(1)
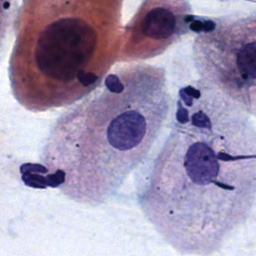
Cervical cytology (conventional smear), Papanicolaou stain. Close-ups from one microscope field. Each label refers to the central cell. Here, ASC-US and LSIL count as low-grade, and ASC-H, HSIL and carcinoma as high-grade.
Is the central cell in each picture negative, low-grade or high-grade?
Interpretation: negative for intraepithelial lesion or malignancy (NILM).
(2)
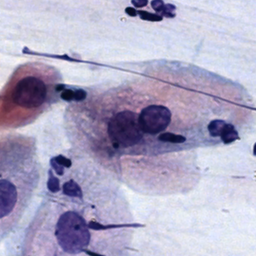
Seen here: negative for intraepithelial lesion or malignancy (NILM).
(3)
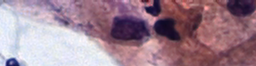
Interpretation: negative for intraepithelial lesion or malignancy (NILM).